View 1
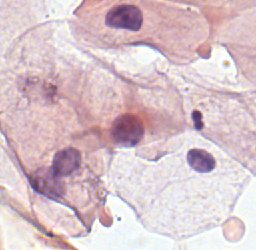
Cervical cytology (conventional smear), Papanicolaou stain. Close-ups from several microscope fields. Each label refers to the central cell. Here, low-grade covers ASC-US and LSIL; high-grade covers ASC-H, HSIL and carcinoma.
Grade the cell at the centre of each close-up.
Seen here: negative for intraepithelial lesion or malignancy (NILM).
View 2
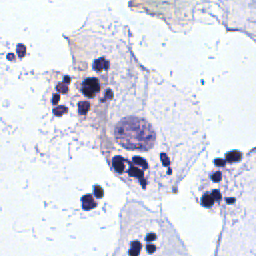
Negative for intraepithelial lesion or malignancy (NILM).
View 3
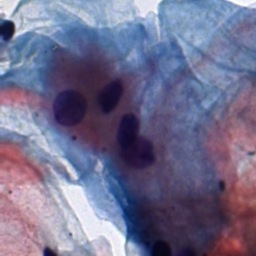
Interpretation: negative for intraepithelial lesion or malignancy (NILM).
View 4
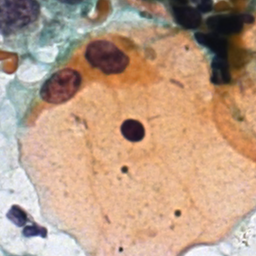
Negative for intraepithelial lesion or malignancy (NILM).